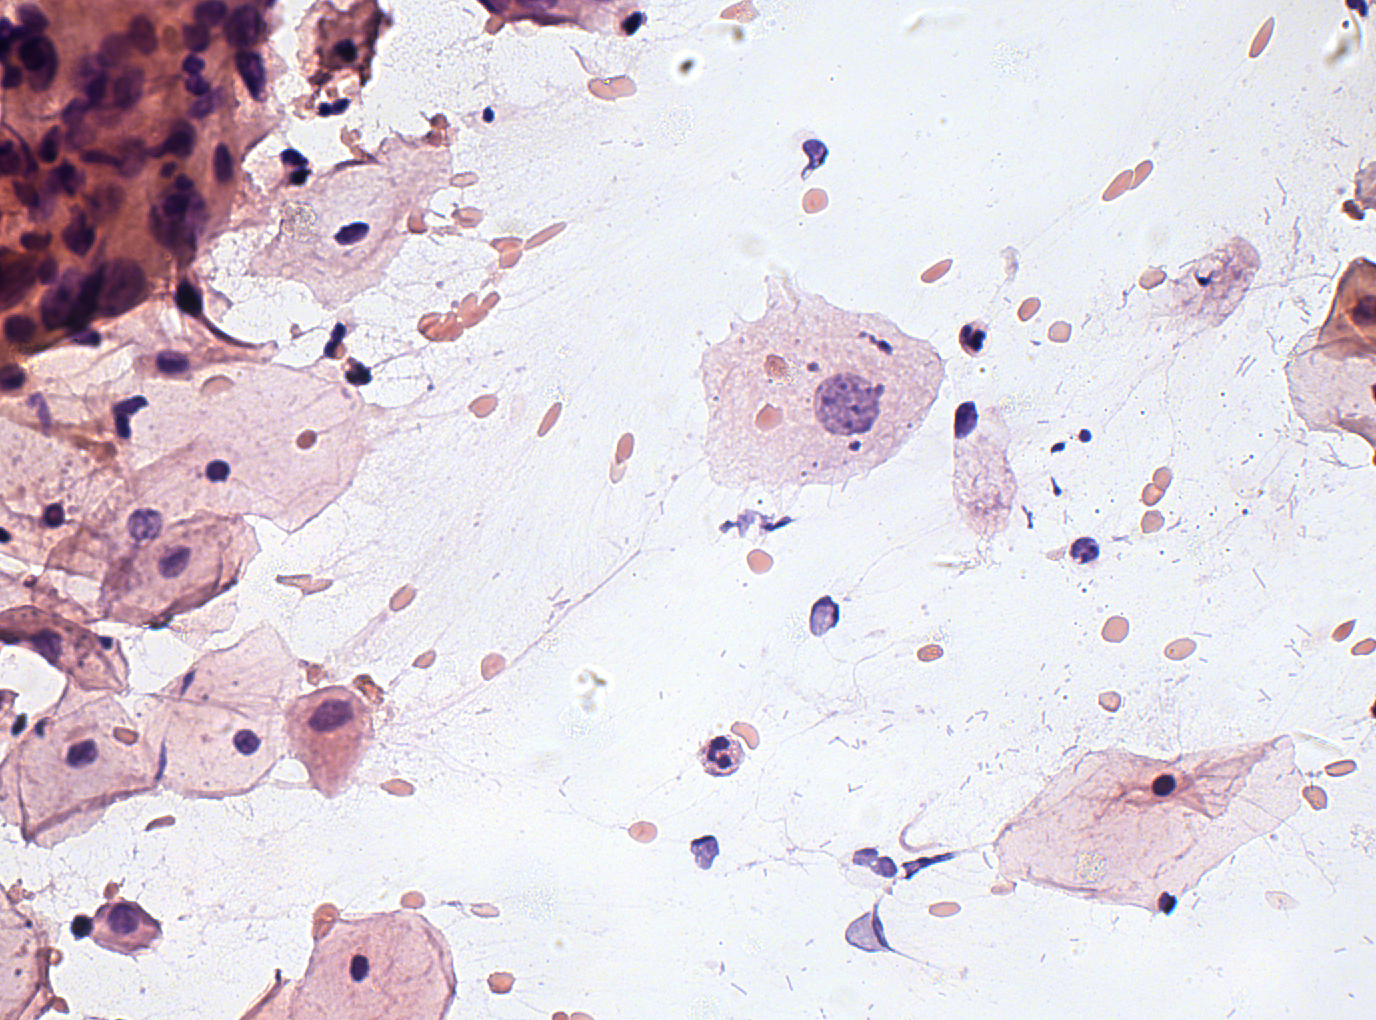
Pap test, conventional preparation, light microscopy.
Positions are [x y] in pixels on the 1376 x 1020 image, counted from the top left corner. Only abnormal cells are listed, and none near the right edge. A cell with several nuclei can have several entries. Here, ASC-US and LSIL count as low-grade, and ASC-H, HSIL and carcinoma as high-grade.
- [248 27]: low-grade
- [144 35]: low-grade
- [115 45]: low-grade
- [252 72]: low-grade
- [134 83]: low-grade
- [182 212]: low-grade
- [83 233]: low-grade
- [124 279]: low-grade
- [70 300]: low-grade
- [842 394]: low-grade
Highest grade among these cells: low-grade (ASC-US or LSIL).